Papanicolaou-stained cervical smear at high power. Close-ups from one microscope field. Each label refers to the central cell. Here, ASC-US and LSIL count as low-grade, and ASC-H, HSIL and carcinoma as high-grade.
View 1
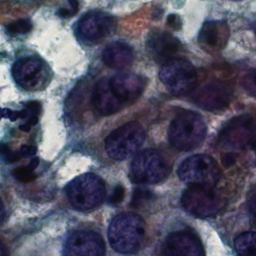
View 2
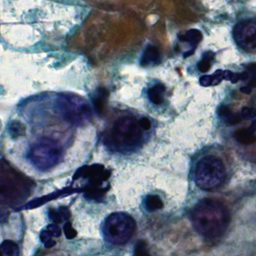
View 1: high-grade range, ASC-H to squamous cell carcinoma
View 2: high-grade range, ASC-H to squamous cell carcinoma